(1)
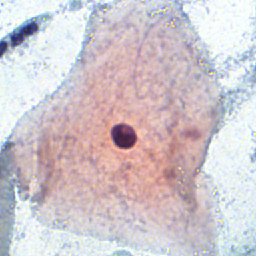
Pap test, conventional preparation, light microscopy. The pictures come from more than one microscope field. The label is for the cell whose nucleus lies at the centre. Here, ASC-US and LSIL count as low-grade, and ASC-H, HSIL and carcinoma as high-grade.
{"grade": "NILM"}
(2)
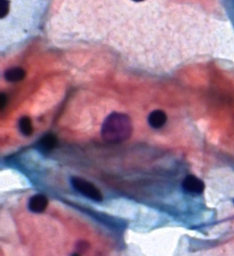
{"grade": "NILM"}
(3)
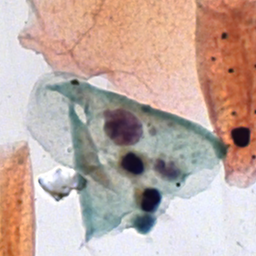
{"grade": "NILM"}
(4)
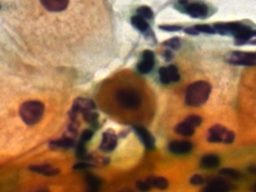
{"grade": "NILM"}